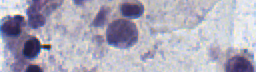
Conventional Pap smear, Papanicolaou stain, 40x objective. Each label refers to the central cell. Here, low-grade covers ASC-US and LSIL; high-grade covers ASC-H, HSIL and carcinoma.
Grade: NILM